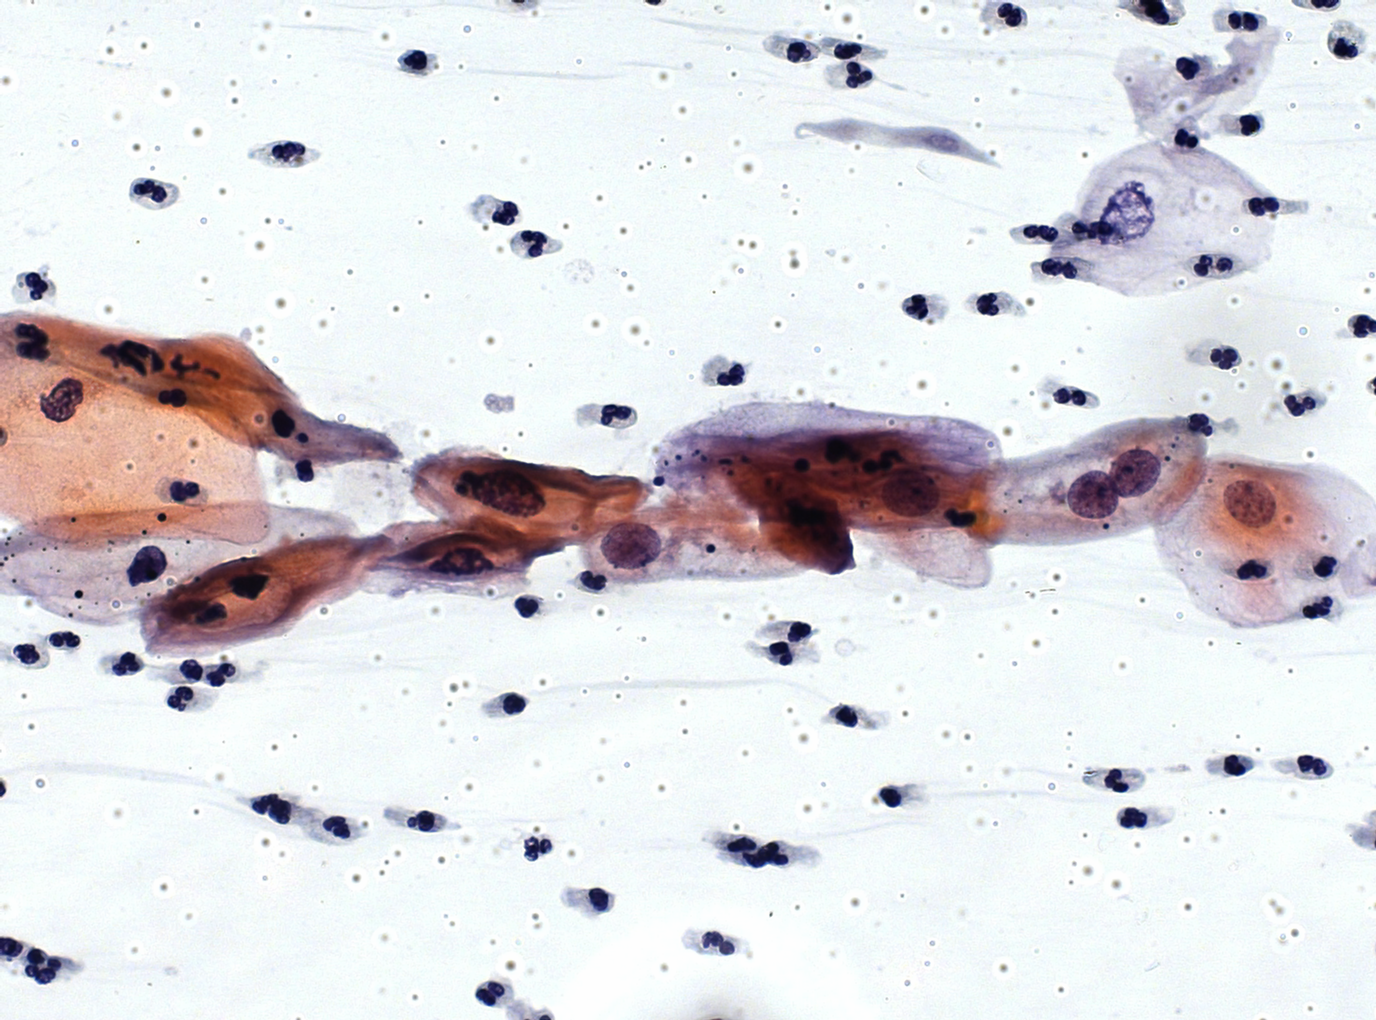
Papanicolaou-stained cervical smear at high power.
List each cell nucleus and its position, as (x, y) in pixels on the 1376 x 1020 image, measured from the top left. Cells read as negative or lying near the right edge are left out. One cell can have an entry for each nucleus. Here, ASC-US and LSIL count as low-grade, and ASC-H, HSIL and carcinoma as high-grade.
Low-grade (ASC-US or LSIL): (1129, 215); (67, 398); (1135, 475); (510, 488); (913, 491); (1094, 492); (1252, 498); (632, 541); (463, 560); (250, 581)
Highest grade among these cells: low-grade range, ASC-US to LSIL.